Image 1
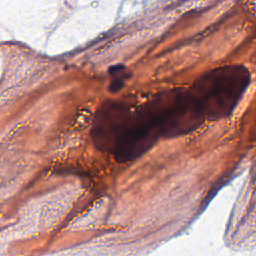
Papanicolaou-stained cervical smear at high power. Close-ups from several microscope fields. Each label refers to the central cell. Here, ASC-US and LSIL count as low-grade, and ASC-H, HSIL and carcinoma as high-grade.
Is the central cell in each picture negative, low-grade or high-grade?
Classified as low-grade.
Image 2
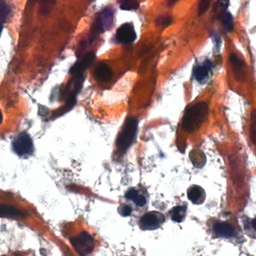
Interpretation: high-grade range, ASC-H to squamous cell carcinoma.
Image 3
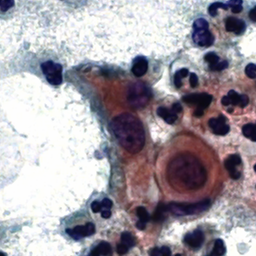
Interpretation: high-grade range, ASC-H to squamous cell carcinoma.